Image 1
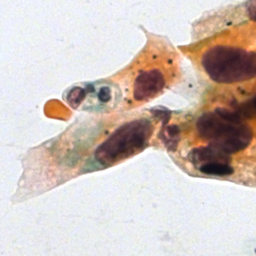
Papanicolaou-stained cervical smear at high power.
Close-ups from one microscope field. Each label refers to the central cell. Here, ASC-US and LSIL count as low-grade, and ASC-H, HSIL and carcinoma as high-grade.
{"grade": "high-grade"}
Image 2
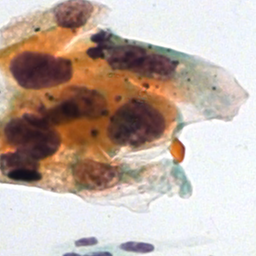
{"grade": "high-grade"}